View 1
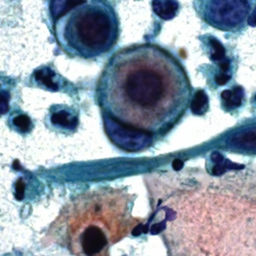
Cervical cytology (conventional smear), Papanicolaou stain.
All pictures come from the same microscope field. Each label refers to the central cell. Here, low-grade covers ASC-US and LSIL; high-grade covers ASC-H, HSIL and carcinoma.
Seen here: high-grade range, ASC-H to squamous cell carcinoma.
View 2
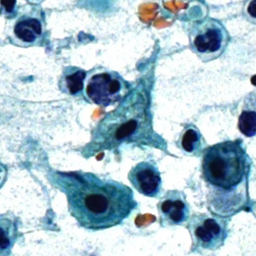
Classified as negative (NILM).
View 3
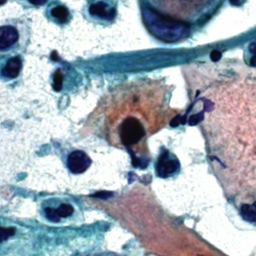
Interpretation: low-grade range, ASC-US to LSIL.